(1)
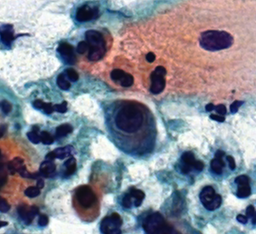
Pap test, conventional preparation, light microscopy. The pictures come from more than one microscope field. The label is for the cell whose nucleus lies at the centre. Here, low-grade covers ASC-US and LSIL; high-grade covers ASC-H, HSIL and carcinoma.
Interpretation: high-grade range, ASC-H to squamous cell carcinoma.
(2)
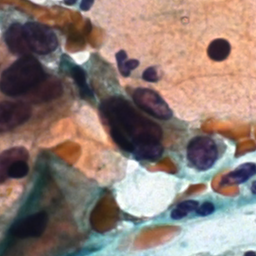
Seen here: high-grade range, ASC-H to squamous cell carcinoma.
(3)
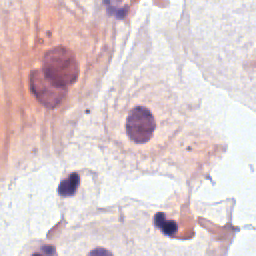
Read as negative for intraepithelial lesion or malignancy (NILM).
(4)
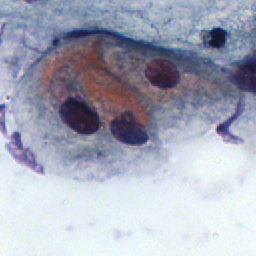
Interpretation: negative for intraepithelial lesion or malignancy (NILM).
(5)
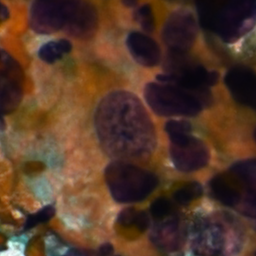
Interpretation: high-grade range, ASC-H to squamous cell carcinoma.
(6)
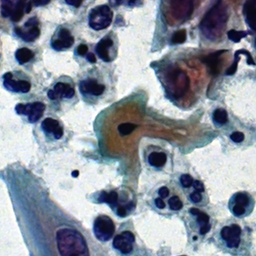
Seen here: low-grade (ASC-US or LSIL).